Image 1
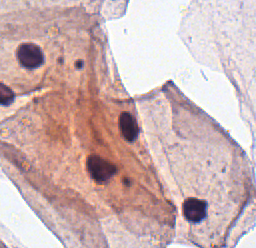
Cervical cytology (conventional smear), Papanicolaou stain.
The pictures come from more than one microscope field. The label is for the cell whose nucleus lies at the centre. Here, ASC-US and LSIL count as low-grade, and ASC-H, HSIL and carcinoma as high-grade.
Interpretation: NILM.
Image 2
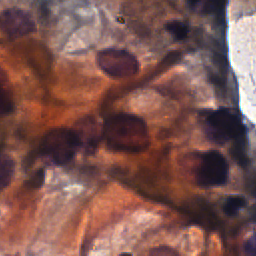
Read as atypical or low-grade squamous change (ASC-US or LSIL).